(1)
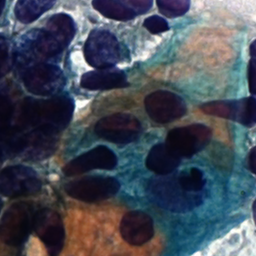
Conventional Pap smear, Papanicolaou stain, 40x objective.
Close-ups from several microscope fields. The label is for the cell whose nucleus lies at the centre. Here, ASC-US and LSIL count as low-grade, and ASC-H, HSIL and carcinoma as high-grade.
Seen here: high-grade.
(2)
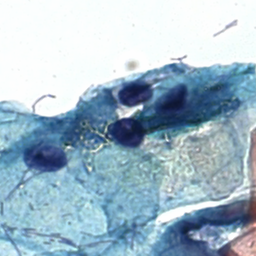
Classified as NILM.
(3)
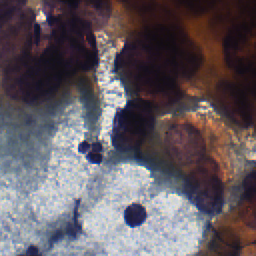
Classified as high-grade.
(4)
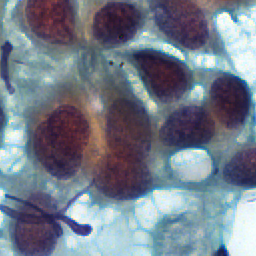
Classified as high-grade.
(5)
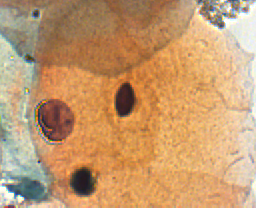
Read as NILM.